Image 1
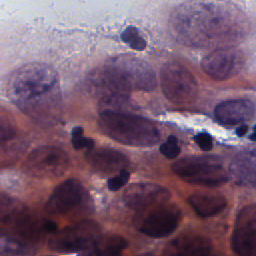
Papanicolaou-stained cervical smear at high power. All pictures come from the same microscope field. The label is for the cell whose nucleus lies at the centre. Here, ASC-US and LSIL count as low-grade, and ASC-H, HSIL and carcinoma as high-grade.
Interpretation: high-grade.
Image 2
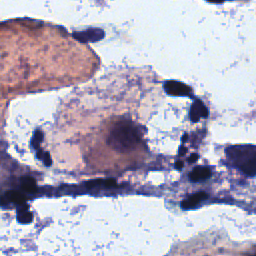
Negative (NILM).
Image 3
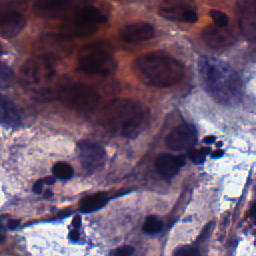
Interpretation: high-grade.
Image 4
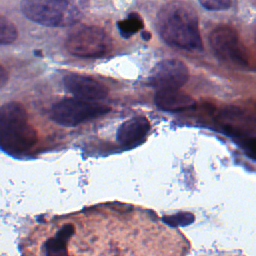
Seen here: high-grade.
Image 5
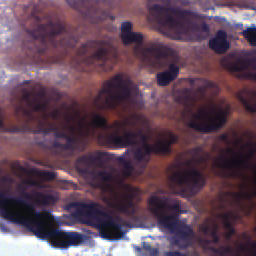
Classified as high-grade.